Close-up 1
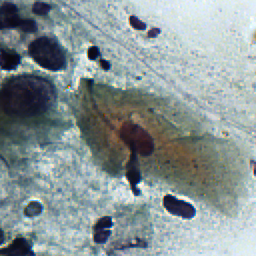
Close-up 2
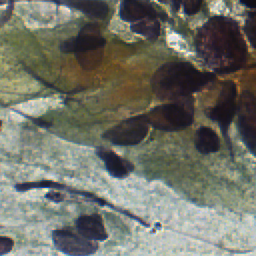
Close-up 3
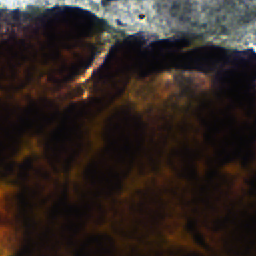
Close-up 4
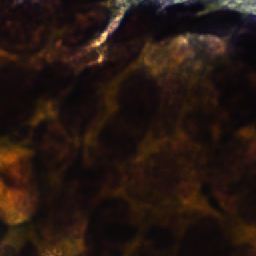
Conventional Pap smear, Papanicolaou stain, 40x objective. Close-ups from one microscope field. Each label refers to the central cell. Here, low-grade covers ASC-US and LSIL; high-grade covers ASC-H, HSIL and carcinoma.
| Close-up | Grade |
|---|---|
| 1 | negative for intraepithelial lesion or malignancy (NILM) |
| 2 | negative for intraepithelial lesion or malignancy (NILM) |
| 3 | high-grade range, ASC-H to squamous cell carcinoma |
| 4 | high-grade range, ASC-H to squamous cell carcinoma |